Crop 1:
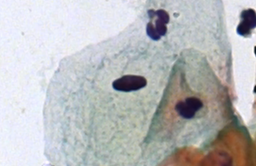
Cervical cytology (conventional smear), Papanicolaou stain.
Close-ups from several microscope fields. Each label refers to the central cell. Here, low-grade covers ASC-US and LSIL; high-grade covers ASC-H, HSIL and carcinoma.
{"grade": "NILM"}
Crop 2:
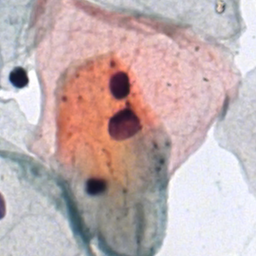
{"grade": "NILM"}
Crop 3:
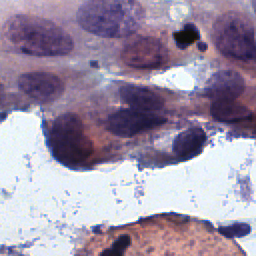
{"grade": "high-grade"}